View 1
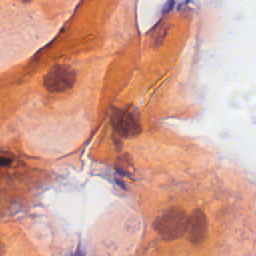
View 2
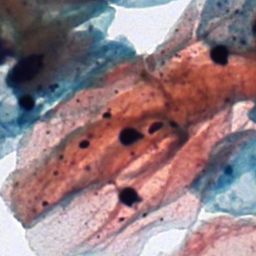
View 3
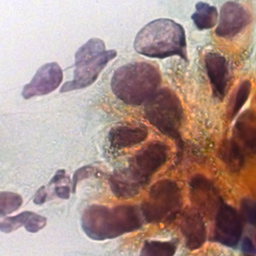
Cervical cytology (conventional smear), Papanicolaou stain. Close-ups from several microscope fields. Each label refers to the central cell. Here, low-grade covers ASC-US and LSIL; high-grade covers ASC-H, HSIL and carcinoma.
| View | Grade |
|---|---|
| 1 | negative (NILM) |
| 2 | negative (NILM) |
| 3 | high-grade (ASC-H or worse) |